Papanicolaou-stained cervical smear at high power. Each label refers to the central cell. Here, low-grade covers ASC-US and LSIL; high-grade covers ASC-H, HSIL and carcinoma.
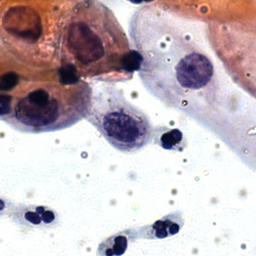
Read as NILM.